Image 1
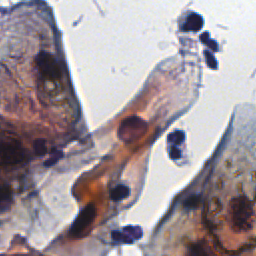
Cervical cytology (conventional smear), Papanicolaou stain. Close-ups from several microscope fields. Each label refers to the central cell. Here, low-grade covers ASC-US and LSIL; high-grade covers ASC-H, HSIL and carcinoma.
Grade: negative for intraepithelial lesion or malignancy (NILM)
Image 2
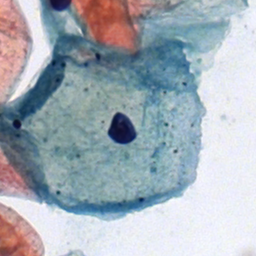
Grade: negative for intraepithelial lesion or malignancy (NILM)
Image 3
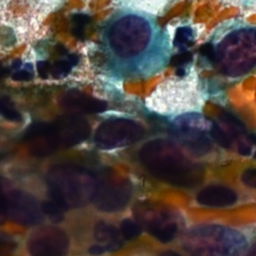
Grade: high-grade squamous abnormality (ASC-H, HSIL or carcinoma)
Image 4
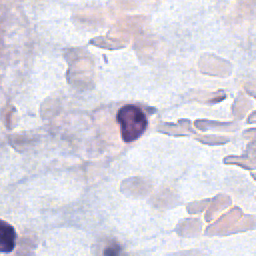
Grade: negative for intraepithelial lesion or malignancy (NILM)
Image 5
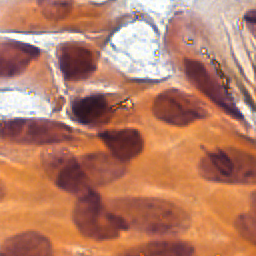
Grade: low-grade (ASC-US or LSIL)
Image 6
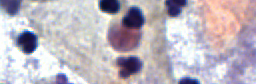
Grade: negative for intraepithelial lesion or malignancy (NILM)